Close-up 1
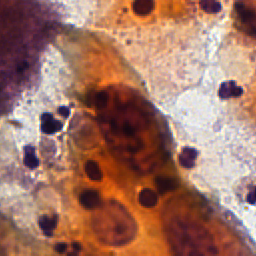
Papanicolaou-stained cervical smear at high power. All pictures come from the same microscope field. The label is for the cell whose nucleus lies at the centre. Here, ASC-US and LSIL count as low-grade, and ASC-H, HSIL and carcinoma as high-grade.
{"grade": "low-grade"}
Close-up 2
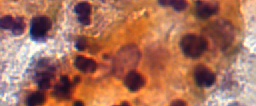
{"grade": "NILM"}
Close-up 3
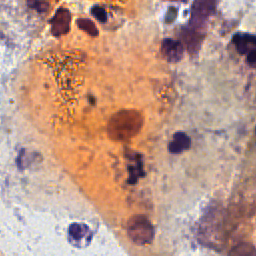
{"grade": "NILM"}
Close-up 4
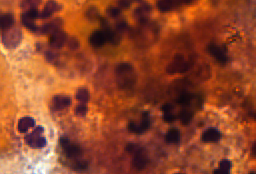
{"grade": "NILM"}
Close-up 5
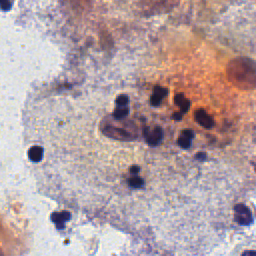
{"grade": "NILM"}